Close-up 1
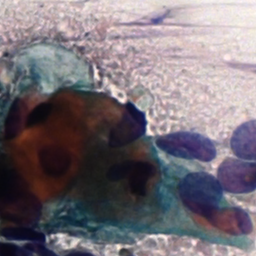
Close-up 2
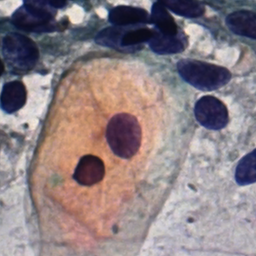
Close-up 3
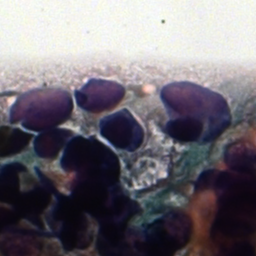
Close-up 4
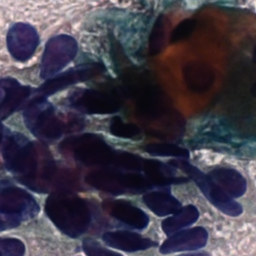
Conventional Pap smear, Papanicolaou stain, 40x objective.
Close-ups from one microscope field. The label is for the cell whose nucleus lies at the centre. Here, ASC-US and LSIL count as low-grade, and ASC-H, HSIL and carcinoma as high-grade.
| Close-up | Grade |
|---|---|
| 1 | high-grade range, ASC-H to squamous cell carcinoma |
| 2 | NILM |
| 3 | high-grade range, ASC-H to squamous cell carcinoma |
| 4 | high-grade range, ASC-H to squamous cell carcinoma |